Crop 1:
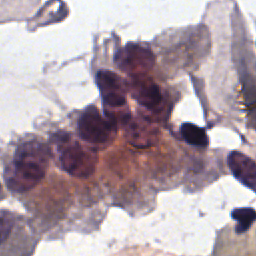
Pap test, conventional preparation, light microscopy.
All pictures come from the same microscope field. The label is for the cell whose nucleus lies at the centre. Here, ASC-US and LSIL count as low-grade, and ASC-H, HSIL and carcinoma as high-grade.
Grade: negative for intraepithelial lesion or malignancy (NILM)
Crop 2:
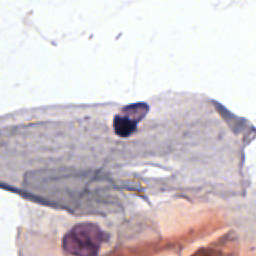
Grade: negative for intraepithelial lesion or malignancy (NILM)
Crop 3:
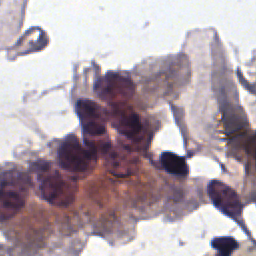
Grade: negative for intraepithelial lesion or malignancy (NILM)
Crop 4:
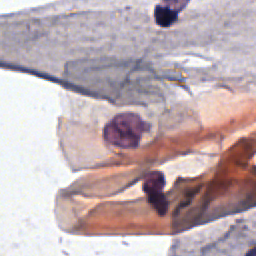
Grade: low-grade (ASC-US or LSIL)
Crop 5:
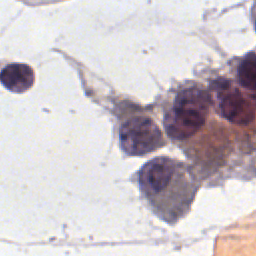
Grade: negative for intraepithelial lesion or malignancy (NILM)